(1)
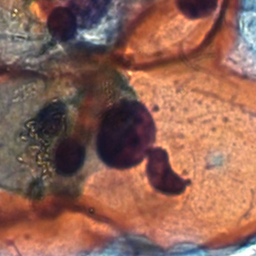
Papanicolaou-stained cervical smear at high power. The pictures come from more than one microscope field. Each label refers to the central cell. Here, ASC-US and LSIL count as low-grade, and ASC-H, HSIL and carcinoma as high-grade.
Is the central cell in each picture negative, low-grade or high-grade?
Interpretation: low-grade.
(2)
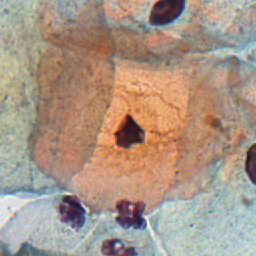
Read as NILM.
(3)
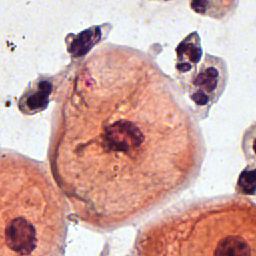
Seen here: NILM.
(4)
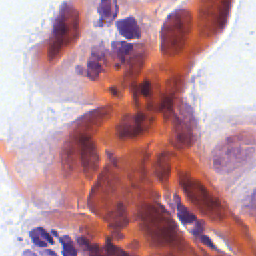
Low-grade.
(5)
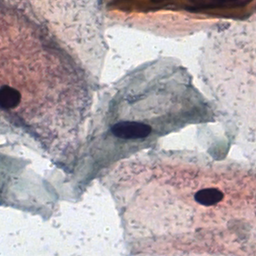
Interpretation: NILM.